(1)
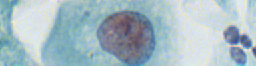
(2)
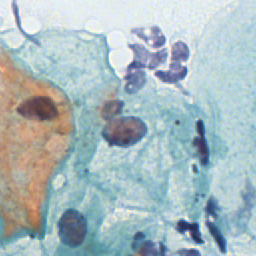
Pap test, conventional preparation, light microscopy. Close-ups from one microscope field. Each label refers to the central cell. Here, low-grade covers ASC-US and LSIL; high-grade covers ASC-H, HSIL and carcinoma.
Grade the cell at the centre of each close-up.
Image 1: low-grade range, ASC-US to LSIL
Image 2: negative for intraepithelial lesion or malignancy (NILM)